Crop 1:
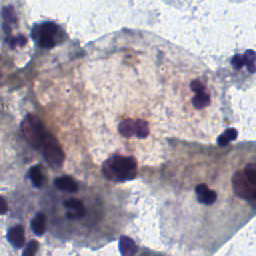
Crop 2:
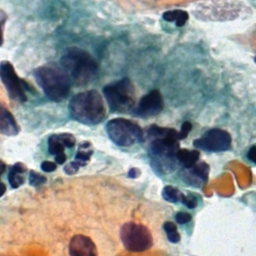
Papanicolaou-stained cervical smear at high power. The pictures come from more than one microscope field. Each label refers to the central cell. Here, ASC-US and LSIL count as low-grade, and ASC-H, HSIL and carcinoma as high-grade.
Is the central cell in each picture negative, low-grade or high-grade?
Crop 1: NILM
Crop 2: NILM